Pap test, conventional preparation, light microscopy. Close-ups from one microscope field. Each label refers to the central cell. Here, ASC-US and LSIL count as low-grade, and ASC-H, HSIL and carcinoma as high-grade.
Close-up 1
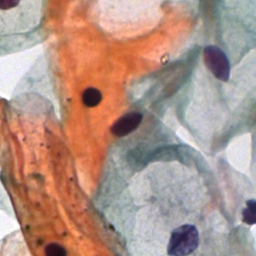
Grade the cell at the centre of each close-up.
Read as NILM.
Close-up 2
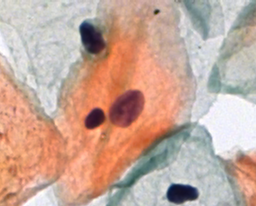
Classified as NILM.